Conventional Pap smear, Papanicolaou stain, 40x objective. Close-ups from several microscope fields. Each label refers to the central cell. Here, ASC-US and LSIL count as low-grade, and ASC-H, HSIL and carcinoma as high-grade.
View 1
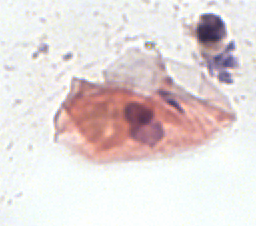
Negative for intraepithelial lesion or malignancy (NILM).
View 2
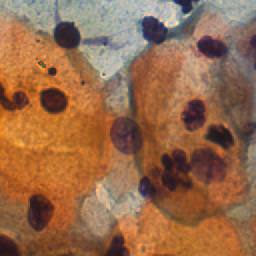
Classified as negative for intraepithelial lesion or malignancy (NILM).
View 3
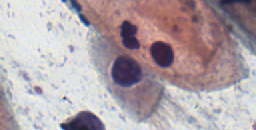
Negative for intraepithelial lesion or malignancy (NILM).
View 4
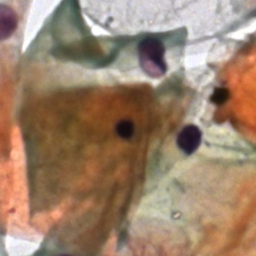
Negative for intraepithelial lesion or malignancy (NILM).
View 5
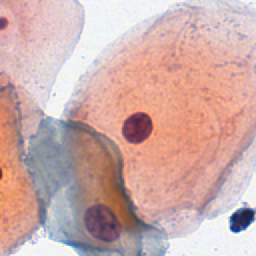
Seen here: negative for intraepithelial lesion or malignancy (NILM).
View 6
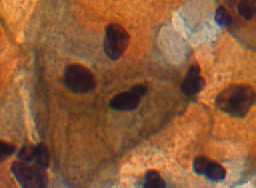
Seen here: negative for intraepithelial lesion or malignancy (NILM).